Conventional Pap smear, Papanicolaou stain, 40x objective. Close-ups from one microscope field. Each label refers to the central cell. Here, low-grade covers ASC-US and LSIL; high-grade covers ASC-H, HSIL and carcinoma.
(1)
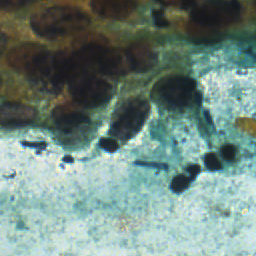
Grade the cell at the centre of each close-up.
Interpretation: high-grade.
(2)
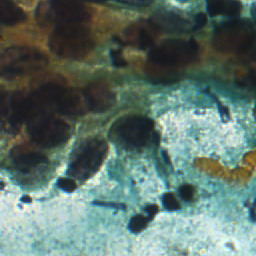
Interpretation: high-grade.
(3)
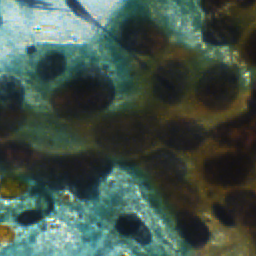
Read as high-grade.
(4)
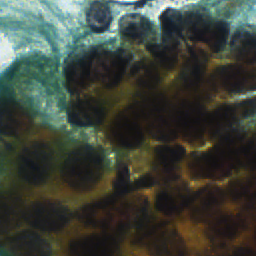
Seen here: high-grade.
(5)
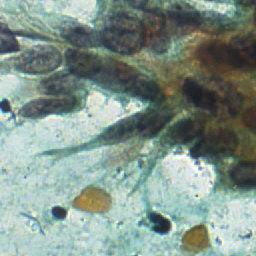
Read as high-grade.
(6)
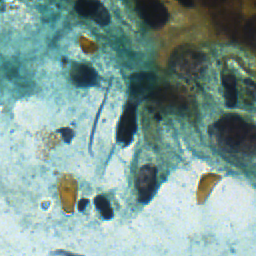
Read as high-grade.
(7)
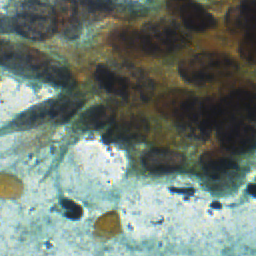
Read as high-grade.
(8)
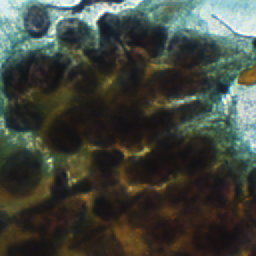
High-grade.